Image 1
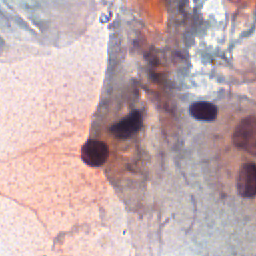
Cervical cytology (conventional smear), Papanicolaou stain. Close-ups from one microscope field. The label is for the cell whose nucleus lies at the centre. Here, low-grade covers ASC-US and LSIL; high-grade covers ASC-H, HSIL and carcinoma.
{"grade": "NILM"}
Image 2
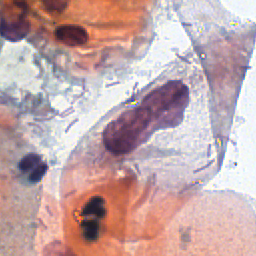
{"grade": "low-grade"}
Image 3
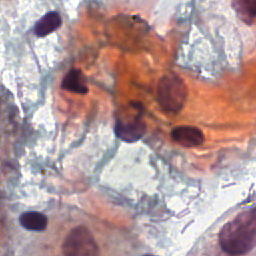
{"grade": "NILM"}